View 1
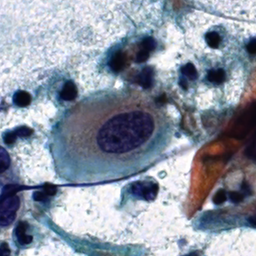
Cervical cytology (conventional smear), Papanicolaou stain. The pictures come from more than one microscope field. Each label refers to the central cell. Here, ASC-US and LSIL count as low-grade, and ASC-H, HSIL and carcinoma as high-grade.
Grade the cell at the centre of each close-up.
High-grade range, ASC-H to squamous cell carcinoma.
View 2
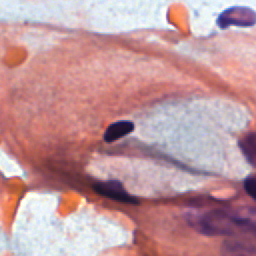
Read as NILM.
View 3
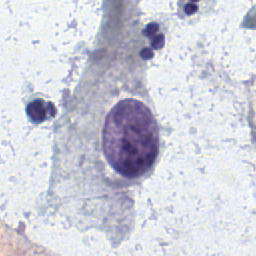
Classified as low-grade.
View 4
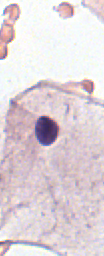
NILM.
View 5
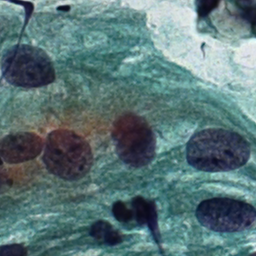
Low-grade.